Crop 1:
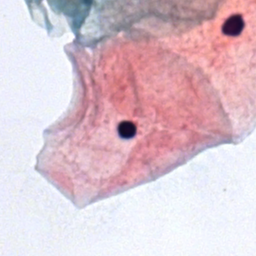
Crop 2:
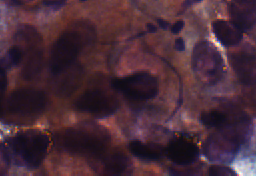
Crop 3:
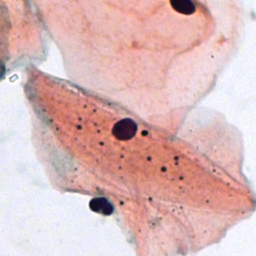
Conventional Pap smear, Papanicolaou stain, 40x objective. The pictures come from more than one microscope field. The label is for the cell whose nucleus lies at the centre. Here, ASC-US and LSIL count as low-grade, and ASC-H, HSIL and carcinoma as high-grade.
Crop 1: negative for intraepithelial lesion or malignancy (NILM)
Crop 2: negative for intraepithelial lesion or malignancy (NILM)
Crop 3: negative for intraepithelial lesion or malignancy (NILM)